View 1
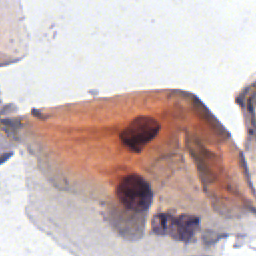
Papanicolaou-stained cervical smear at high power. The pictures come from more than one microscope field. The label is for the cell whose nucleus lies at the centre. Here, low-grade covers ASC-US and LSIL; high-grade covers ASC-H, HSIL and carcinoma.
Classified as negative (NILM).
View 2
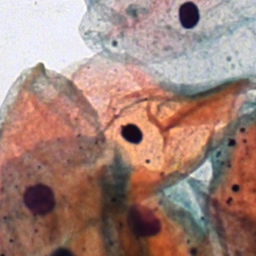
Read as negative (NILM).
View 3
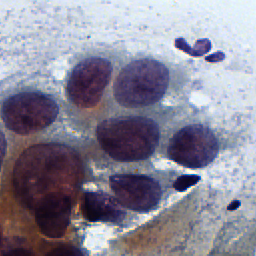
Seen here: high-grade.